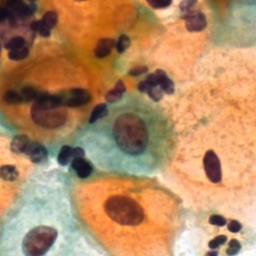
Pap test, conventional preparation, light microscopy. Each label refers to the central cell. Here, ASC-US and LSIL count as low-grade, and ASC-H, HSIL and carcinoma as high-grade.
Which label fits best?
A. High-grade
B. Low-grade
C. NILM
C. NILM